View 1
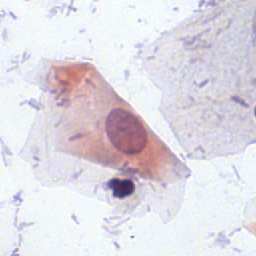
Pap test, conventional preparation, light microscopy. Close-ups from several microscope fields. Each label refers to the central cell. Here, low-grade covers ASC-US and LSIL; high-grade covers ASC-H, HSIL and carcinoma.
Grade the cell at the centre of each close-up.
Interpretation: low-grade.
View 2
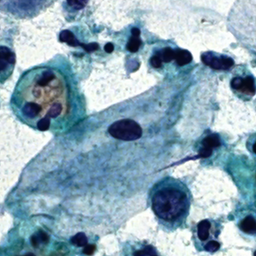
Interpretation: NILM.
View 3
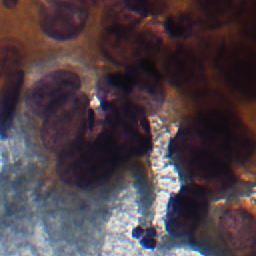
Seen here: high-grade range, ASC-H to squamous cell carcinoma.
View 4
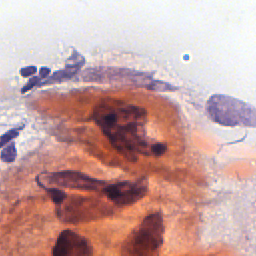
Low-grade.
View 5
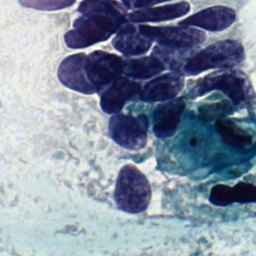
Classified as high-grade range, ASC-H to squamous cell carcinoma.